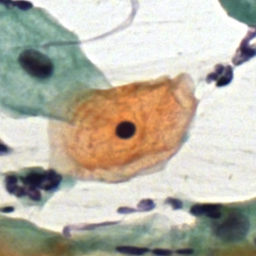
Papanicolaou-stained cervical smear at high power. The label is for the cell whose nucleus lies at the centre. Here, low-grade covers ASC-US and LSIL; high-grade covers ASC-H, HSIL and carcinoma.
Grade: negative (NILM)